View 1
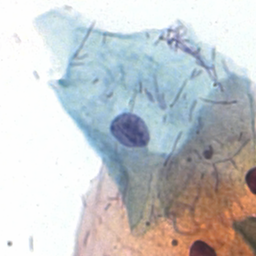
Pap test, conventional preparation, light microscopy.
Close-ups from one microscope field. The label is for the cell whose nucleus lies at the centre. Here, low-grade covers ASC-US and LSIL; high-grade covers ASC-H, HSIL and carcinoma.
Read as negative (NILM).
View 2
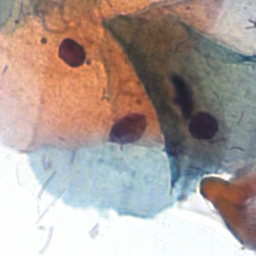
Seen here: negative (NILM).
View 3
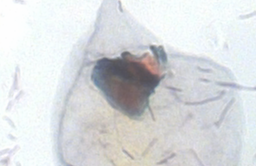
Interpretation: low-grade range, ASC-US to LSIL.
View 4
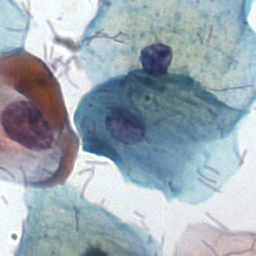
Seen here: negative (NILM).
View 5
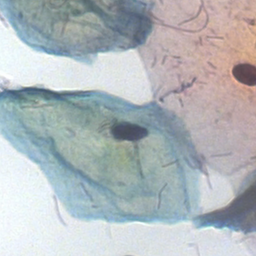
Seen here: negative (NILM).
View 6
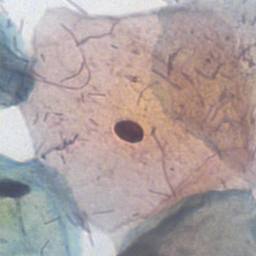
Negative (NILM).
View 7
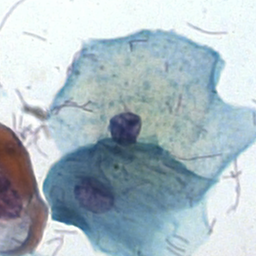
Interpretation: negative (NILM).